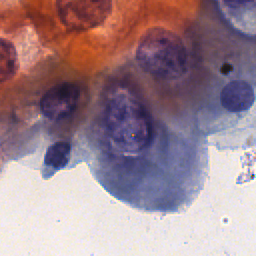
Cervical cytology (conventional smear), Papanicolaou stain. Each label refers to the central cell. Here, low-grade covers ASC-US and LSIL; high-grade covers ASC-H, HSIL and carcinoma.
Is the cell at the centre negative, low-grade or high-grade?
Interpretation: atypical or low-grade squamous change (ASC-US or LSIL).